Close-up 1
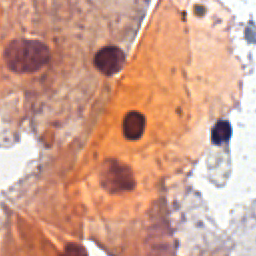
Papanicolaou-stained cervical smear at high power.
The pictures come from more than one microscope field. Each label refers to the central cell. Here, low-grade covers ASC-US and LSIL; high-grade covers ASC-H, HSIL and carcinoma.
Classified as NILM.
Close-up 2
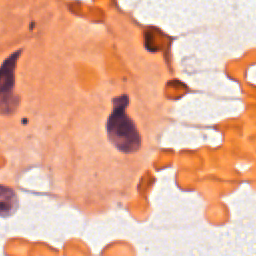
Read as low-grade.
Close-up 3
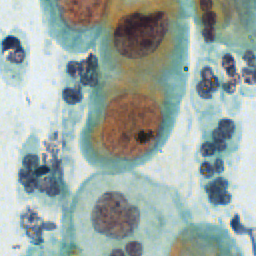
Seen here: high-grade (ASC-H or worse).
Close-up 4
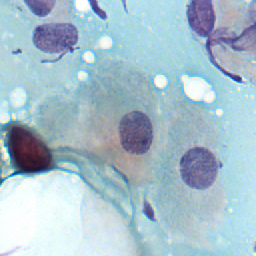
Interpretation: NILM.
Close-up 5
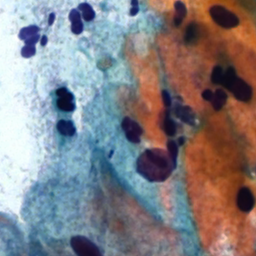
NILM.